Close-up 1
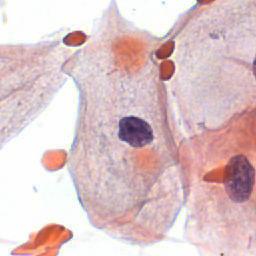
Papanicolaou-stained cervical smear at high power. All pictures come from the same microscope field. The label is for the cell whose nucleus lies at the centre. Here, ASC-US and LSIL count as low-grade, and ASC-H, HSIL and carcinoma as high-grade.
Negative for intraepithelial lesion or malignancy (NILM).
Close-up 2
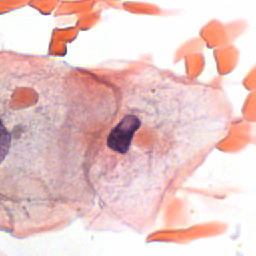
Seen here: negative for intraepithelial lesion or malignancy (NILM).
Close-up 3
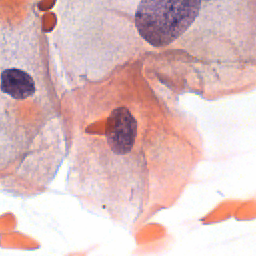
Negative for intraepithelial lesion or malignancy (NILM).
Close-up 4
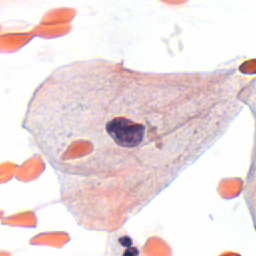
Seen here: negative for intraepithelial lesion or malignancy (NILM).